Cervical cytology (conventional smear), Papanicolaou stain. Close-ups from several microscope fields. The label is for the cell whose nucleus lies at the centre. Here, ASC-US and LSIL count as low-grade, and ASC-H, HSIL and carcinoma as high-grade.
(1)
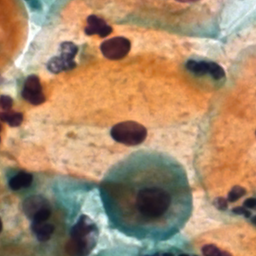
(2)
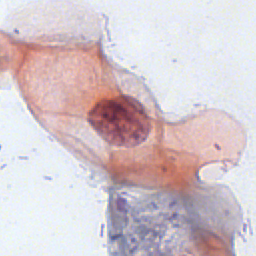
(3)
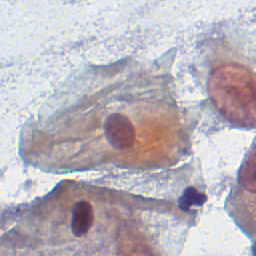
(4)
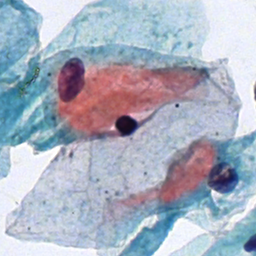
{"image_1": "NILM", "image_2": "low-grade", "image_3": "NILM", "image_4": "NILM"}